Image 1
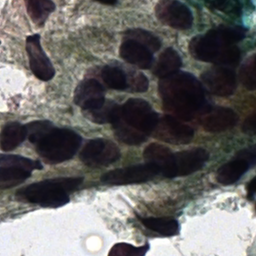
Cervical cytology (conventional smear), Papanicolaou stain.
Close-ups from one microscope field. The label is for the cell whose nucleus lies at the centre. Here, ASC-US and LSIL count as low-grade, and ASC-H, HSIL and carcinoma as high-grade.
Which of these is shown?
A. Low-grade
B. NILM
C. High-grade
C. High-grade
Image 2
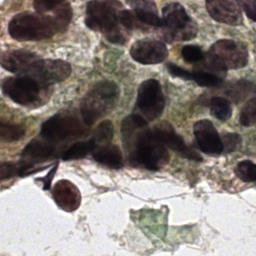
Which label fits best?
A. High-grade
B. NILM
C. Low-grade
A. High-grade